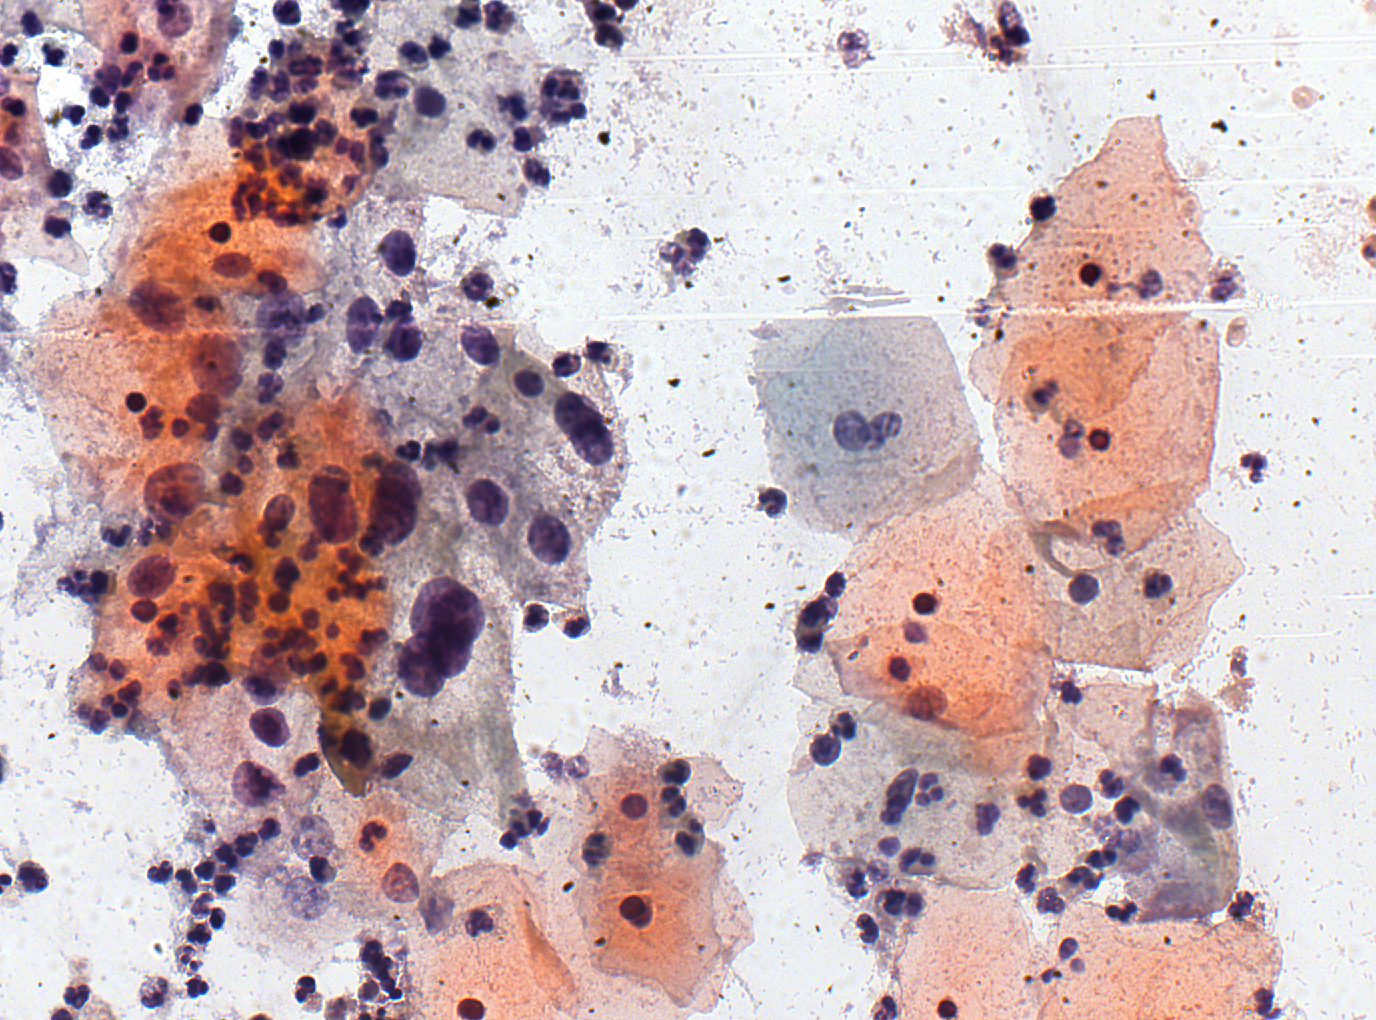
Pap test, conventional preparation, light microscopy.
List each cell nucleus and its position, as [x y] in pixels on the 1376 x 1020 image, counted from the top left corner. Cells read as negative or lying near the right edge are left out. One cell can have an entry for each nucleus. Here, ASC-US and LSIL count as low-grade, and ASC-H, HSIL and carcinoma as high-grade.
Low-grade range, ASC-US to LSIL: [167 301]; [287 317]; [213 366]; [570 406]; [585 442]; [400 475]; [169 486]; [330 507]; [494 507]; [392 516]; [547 532]; [147 577]; [428 602]; [467 607]; [449 652]; [425 662]; [278 672]
Most severe finding listed: low-grade (ASC-US or LSIL).